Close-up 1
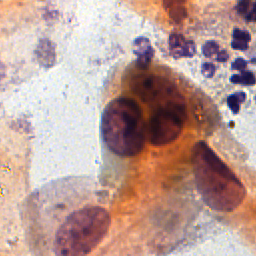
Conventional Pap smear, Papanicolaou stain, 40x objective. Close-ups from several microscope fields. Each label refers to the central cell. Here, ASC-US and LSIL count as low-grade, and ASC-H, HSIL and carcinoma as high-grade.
Read as atypical or low-grade squamous change (ASC-US or LSIL).
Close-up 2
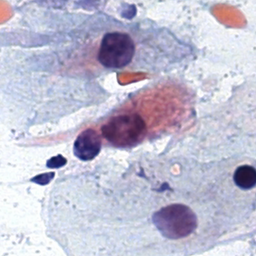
Negative for intraepithelial lesion or malignancy (NILM).